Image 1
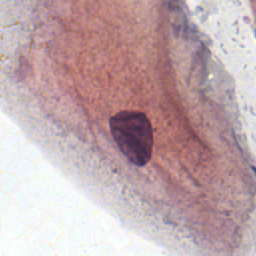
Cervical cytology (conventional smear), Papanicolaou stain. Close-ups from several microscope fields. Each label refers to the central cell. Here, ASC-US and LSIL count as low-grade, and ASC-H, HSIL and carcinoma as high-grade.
Grade: atypical or low-grade squamous change (ASC-US or LSIL)
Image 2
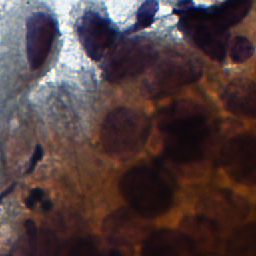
Grade: high-grade
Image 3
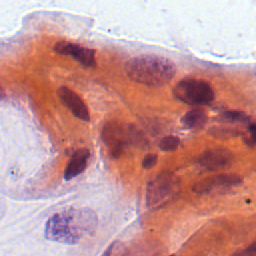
Grade: atypical or low-grade squamous change (ASC-US or LSIL)
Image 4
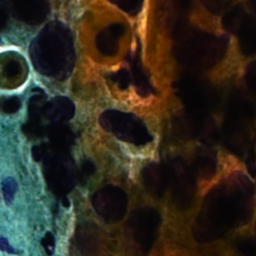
Grade: high-grade
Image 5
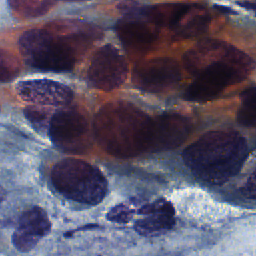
Grade: high-grade
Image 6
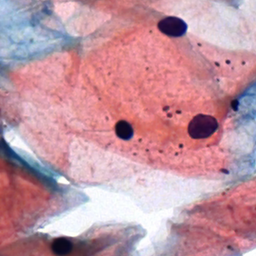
Grade: negative (NILM)